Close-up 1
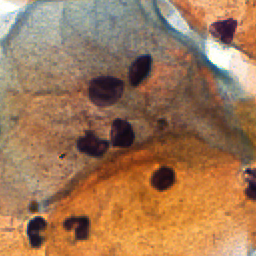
Cervical cytology (conventional smear), Papanicolaou stain.
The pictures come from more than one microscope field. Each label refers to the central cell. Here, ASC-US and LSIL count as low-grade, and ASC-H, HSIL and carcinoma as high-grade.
{"grade": "NILM"}
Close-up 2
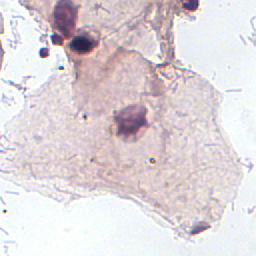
{"grade": "NILM"}
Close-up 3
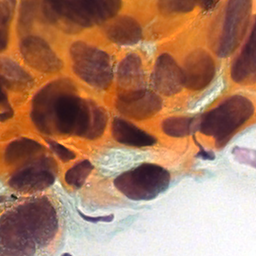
{"grade": "high-grade"}
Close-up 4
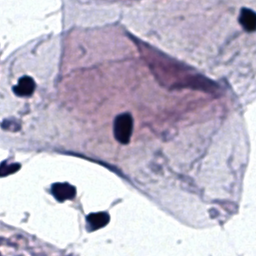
{"grade": "NILM"}
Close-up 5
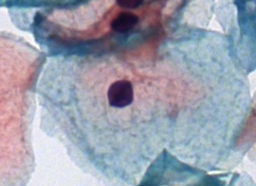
{"grade": "NILM"}
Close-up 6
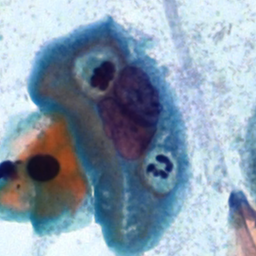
{"grade": "low-grade"}